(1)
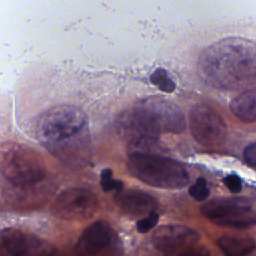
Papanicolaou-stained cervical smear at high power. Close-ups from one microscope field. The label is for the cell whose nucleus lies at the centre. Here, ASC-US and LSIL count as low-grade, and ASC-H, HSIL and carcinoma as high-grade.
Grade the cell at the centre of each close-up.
High-grade.
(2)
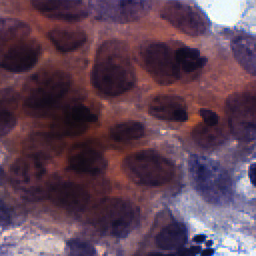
Read as high-grade.
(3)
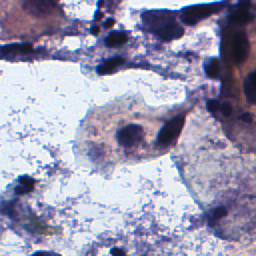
Interpretation: NILM.
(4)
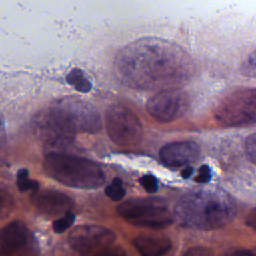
Read as high-grade.